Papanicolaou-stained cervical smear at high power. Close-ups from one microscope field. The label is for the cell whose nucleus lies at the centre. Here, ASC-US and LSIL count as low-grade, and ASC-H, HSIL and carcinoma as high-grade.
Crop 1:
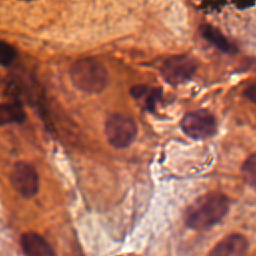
Grade: NILM
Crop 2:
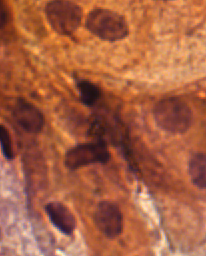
Grade: NILM
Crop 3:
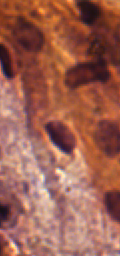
Grade: NILM
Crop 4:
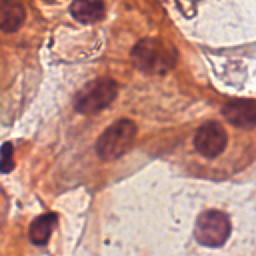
Grade: NILM